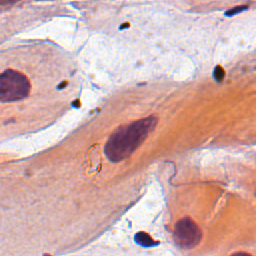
Papanicolaou-stained cervical smear at high power.
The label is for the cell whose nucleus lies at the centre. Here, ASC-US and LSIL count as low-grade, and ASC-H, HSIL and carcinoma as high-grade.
Grade: low-grade